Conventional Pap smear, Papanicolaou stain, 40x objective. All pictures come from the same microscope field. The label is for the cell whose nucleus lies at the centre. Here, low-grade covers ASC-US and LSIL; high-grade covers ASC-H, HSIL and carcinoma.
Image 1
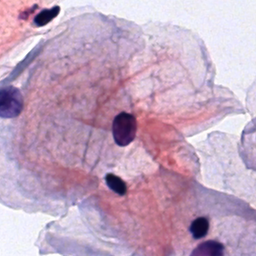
{"grade": "NILM"}
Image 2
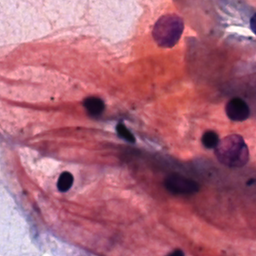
{"grade": "NILM"}
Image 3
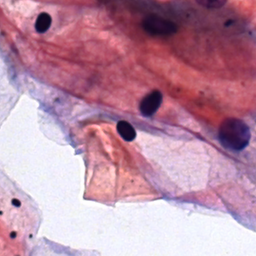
{"grade": "NILM"}
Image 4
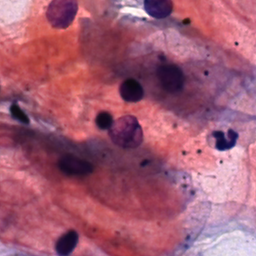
{"grade": "NILM"}
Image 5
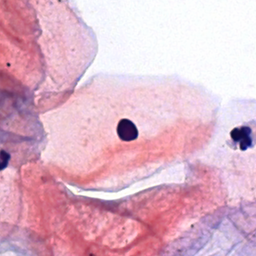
{"grade": "NILM"}
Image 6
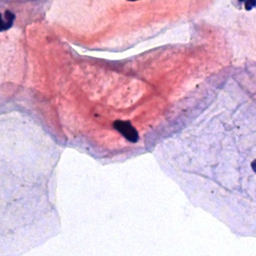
{"grade": "NILM"}